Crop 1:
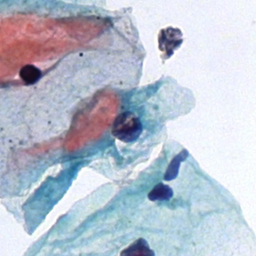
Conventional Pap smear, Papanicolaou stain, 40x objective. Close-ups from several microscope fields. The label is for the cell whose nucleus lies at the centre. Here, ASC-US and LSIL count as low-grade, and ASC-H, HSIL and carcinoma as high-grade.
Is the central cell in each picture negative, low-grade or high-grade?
Negative for intraepithelial lesion or malignancy (NILM).
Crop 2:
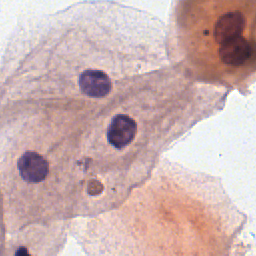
Negative for intraepithelial lesion or malignancy (NILM).
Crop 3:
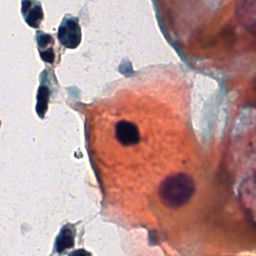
Classified as negative for intraepithelial lesion or malignancy (NILM).
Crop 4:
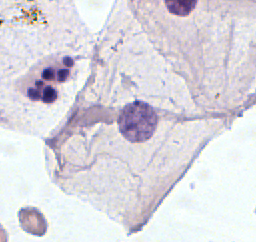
Interpretation: negative for intraepithelial lesion or malignancy (NILM).
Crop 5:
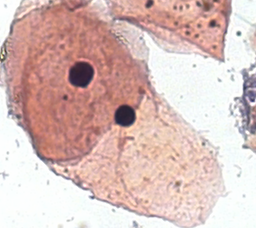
Seen here: negative for intraepithelial lesion or malignancy (NILM).
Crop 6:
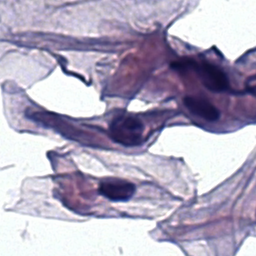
Classified as negative for intraepithelial lesion or malignancy (NILM).
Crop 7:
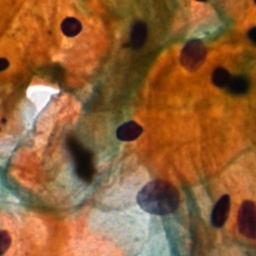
Negative for intraepithelial lesion or malignancy (NILM).
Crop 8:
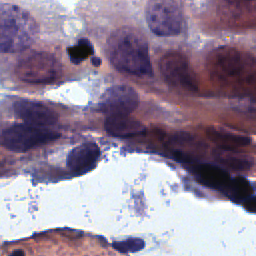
Interpretation: high-grade range, ASC-H to squamous cell carcinoma.